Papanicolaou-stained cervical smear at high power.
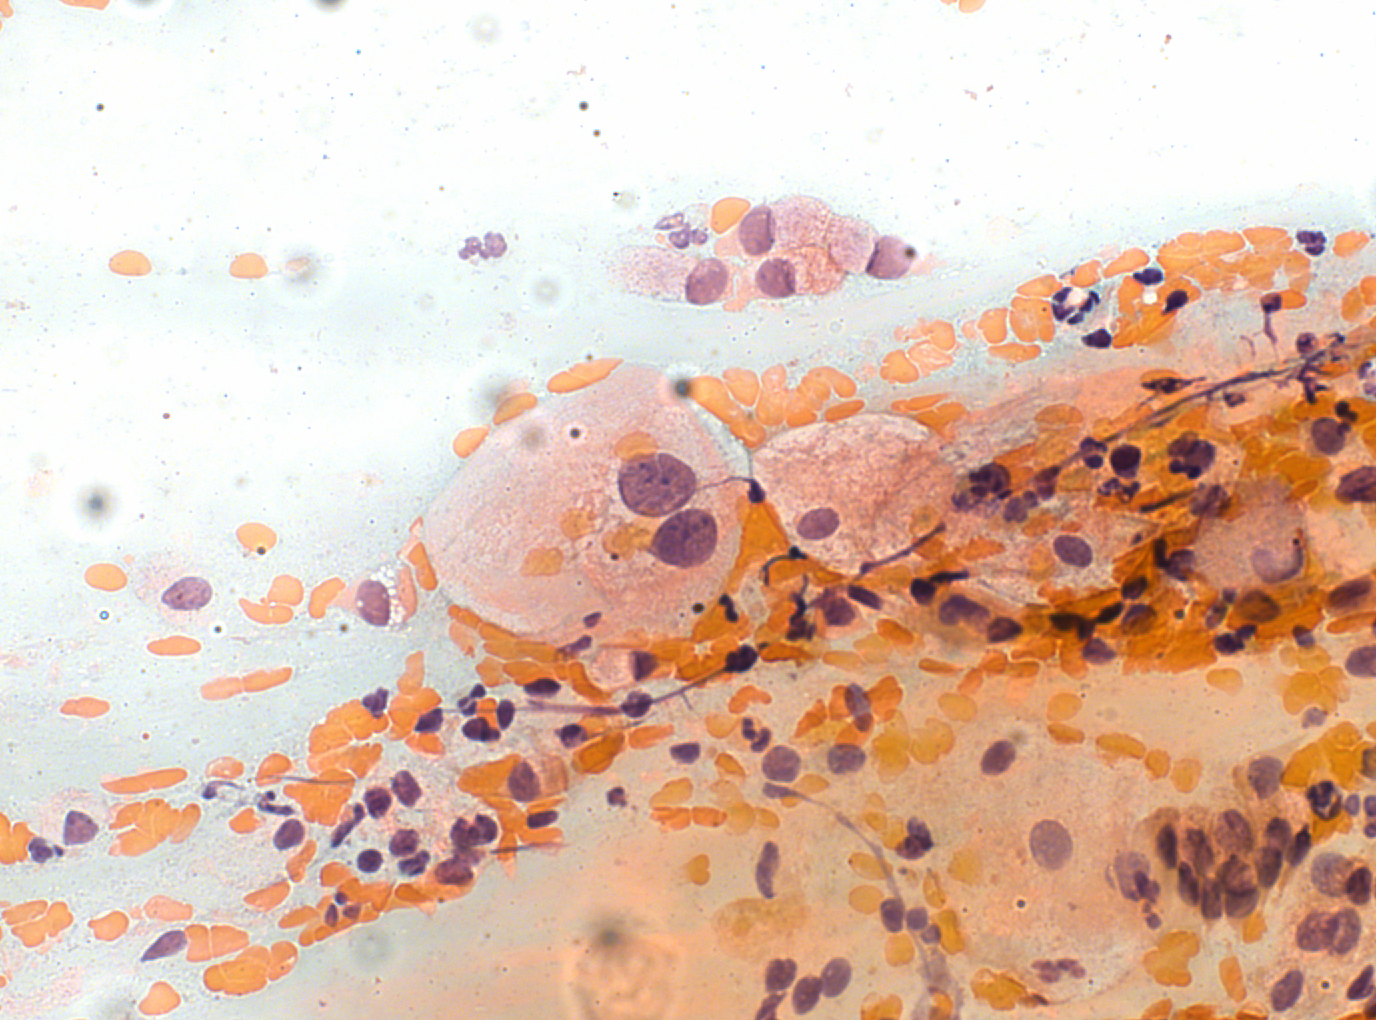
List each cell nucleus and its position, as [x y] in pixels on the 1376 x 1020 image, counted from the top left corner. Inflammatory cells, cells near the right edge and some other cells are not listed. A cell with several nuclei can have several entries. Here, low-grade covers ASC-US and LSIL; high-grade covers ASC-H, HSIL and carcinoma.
Low-grade: [657 486]; [690 541]
Negative for intraepithelial lesion or malignancy (NILM): [754 239]; [899 257]; [779 273]; [714 274]; [822 521]; [1069 547]; [365 602]; [828 607]; [983 609]; [1148 619]; [645 666]; [857 697]; [994 759]; [852 760]; [792 764]; [523 776]; [1239 830]; [1054 842]; [1162 849]; [1198 854]; [1238 861]; [455 869]; [1180 885]; [1220 892]; [1237 900]
Listed nuclei by grade: 25 NILM and 2 low-grade.
Highest grade among these cells: low-grade range, ASC-US to LSIL.